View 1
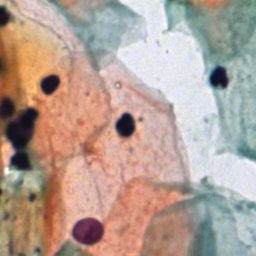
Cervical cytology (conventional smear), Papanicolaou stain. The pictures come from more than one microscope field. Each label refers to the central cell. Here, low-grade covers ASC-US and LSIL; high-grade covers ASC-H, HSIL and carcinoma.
{"grade": "NILM"}
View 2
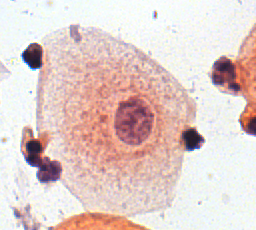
{"grade": "NILM"}
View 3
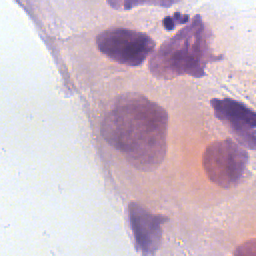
{"grade": "low-grade"}